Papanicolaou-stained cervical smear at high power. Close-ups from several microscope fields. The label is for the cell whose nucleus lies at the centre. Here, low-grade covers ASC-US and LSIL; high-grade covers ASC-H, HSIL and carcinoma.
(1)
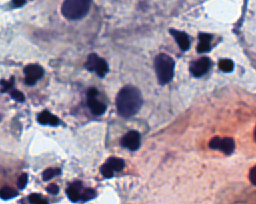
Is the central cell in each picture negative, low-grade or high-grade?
Read as NILM.
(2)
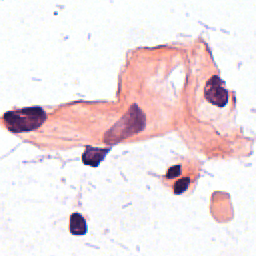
Interpretation: low-grade (ASC-US or LSIL).
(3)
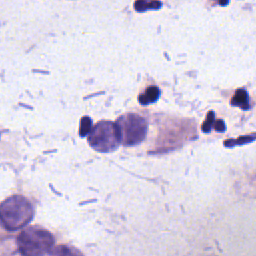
Classified as NILM.
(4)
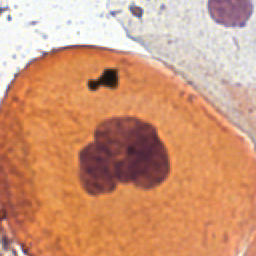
Read as low-grade (ASC-US or LSIL).